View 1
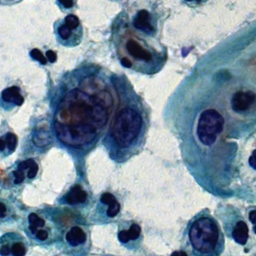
Conventional Pap smear, Papanicolaou stain, 40x objective.
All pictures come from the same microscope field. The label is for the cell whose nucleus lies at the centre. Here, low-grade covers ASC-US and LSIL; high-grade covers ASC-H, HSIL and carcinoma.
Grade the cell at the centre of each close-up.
High-grade (ASC-H or worse).
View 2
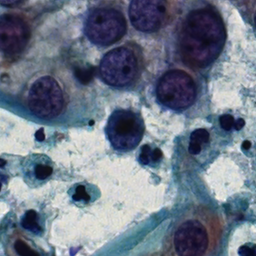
Interpretation: high-grade (ASC-H or worse).
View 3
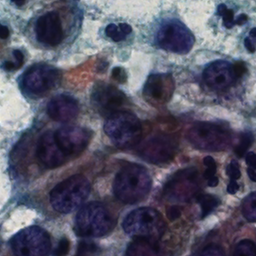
Seen here: high-grade (ASC-H or worse).
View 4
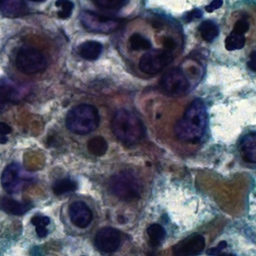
High-grade (ASC-H or worse).
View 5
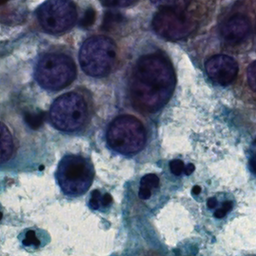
Seen here: high-grade (ASC-H or worse).